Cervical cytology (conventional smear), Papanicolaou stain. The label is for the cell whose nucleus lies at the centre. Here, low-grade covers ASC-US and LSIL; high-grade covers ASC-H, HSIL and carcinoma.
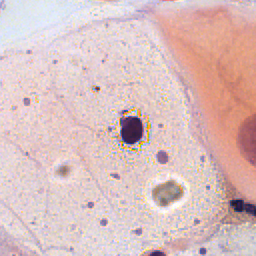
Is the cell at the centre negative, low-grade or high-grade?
Seen here: negative (NILM).